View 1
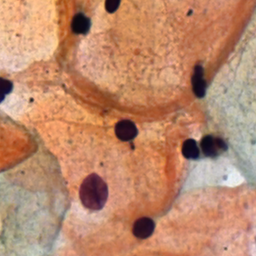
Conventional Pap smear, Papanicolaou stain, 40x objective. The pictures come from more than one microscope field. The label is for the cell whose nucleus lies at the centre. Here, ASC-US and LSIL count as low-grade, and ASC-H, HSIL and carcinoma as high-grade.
Interpretation: negative for intraepithelial lesion or malignancy (NILM).
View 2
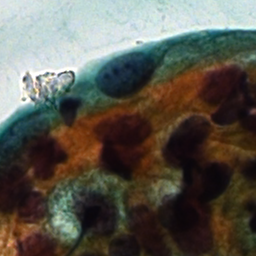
Read as high-grade.
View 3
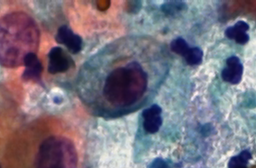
Read as high-grade.
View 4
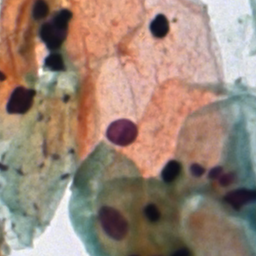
Negative for intraepithelial lesion or malignancy (NILM).
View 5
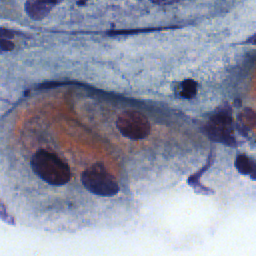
Seen here: negative for intraepithelial lesion or malignancy (NILM).
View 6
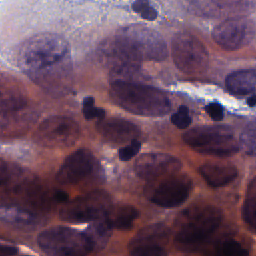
Read as high-grade.